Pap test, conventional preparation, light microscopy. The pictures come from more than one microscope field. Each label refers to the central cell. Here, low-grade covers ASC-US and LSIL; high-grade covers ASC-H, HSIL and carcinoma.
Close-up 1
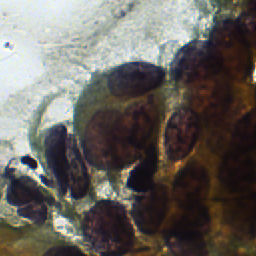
Grade: high-grade
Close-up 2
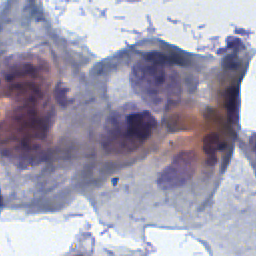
Grade: low-grade range, ASC-US to LSIL
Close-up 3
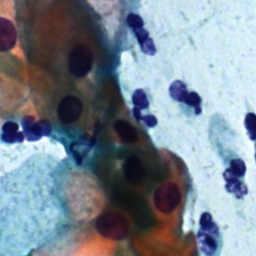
Grade: negative (NILM)
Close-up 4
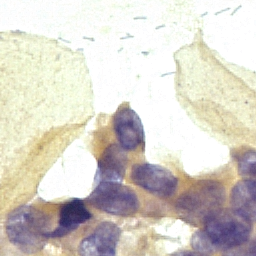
Grade: negative (NILM)
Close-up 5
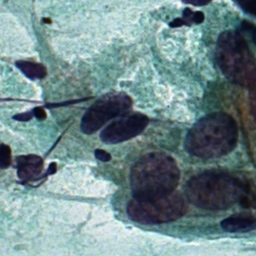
Grade: high-grade
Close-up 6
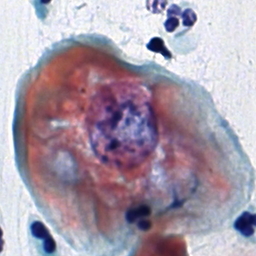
Grade: low-grade range, ASC-US to LSIL
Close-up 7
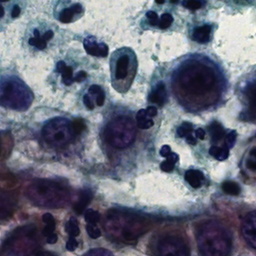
Grade: high-grade
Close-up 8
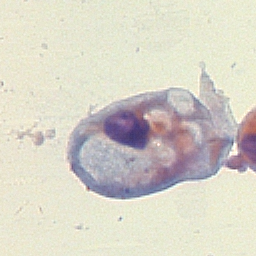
Grade: low-grade range, ASC-US to LSIL